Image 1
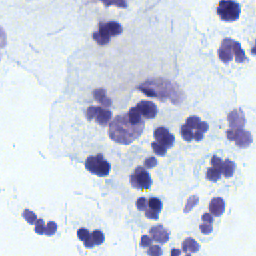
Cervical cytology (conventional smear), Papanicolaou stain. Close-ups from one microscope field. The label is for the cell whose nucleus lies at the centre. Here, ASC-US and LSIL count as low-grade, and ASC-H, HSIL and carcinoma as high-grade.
Read as NILM.
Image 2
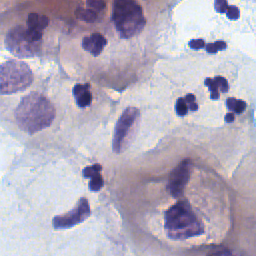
Read as NILM.
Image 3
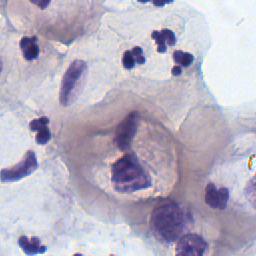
NILM.
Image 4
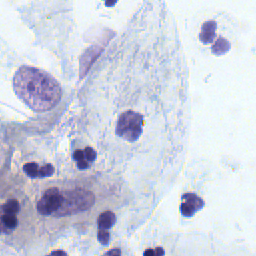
NILM.
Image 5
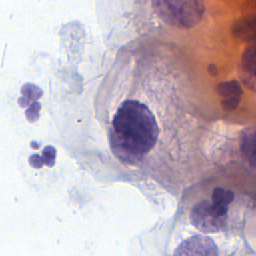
Atypical or low-grade squamous change (ASC-US or LSIL).